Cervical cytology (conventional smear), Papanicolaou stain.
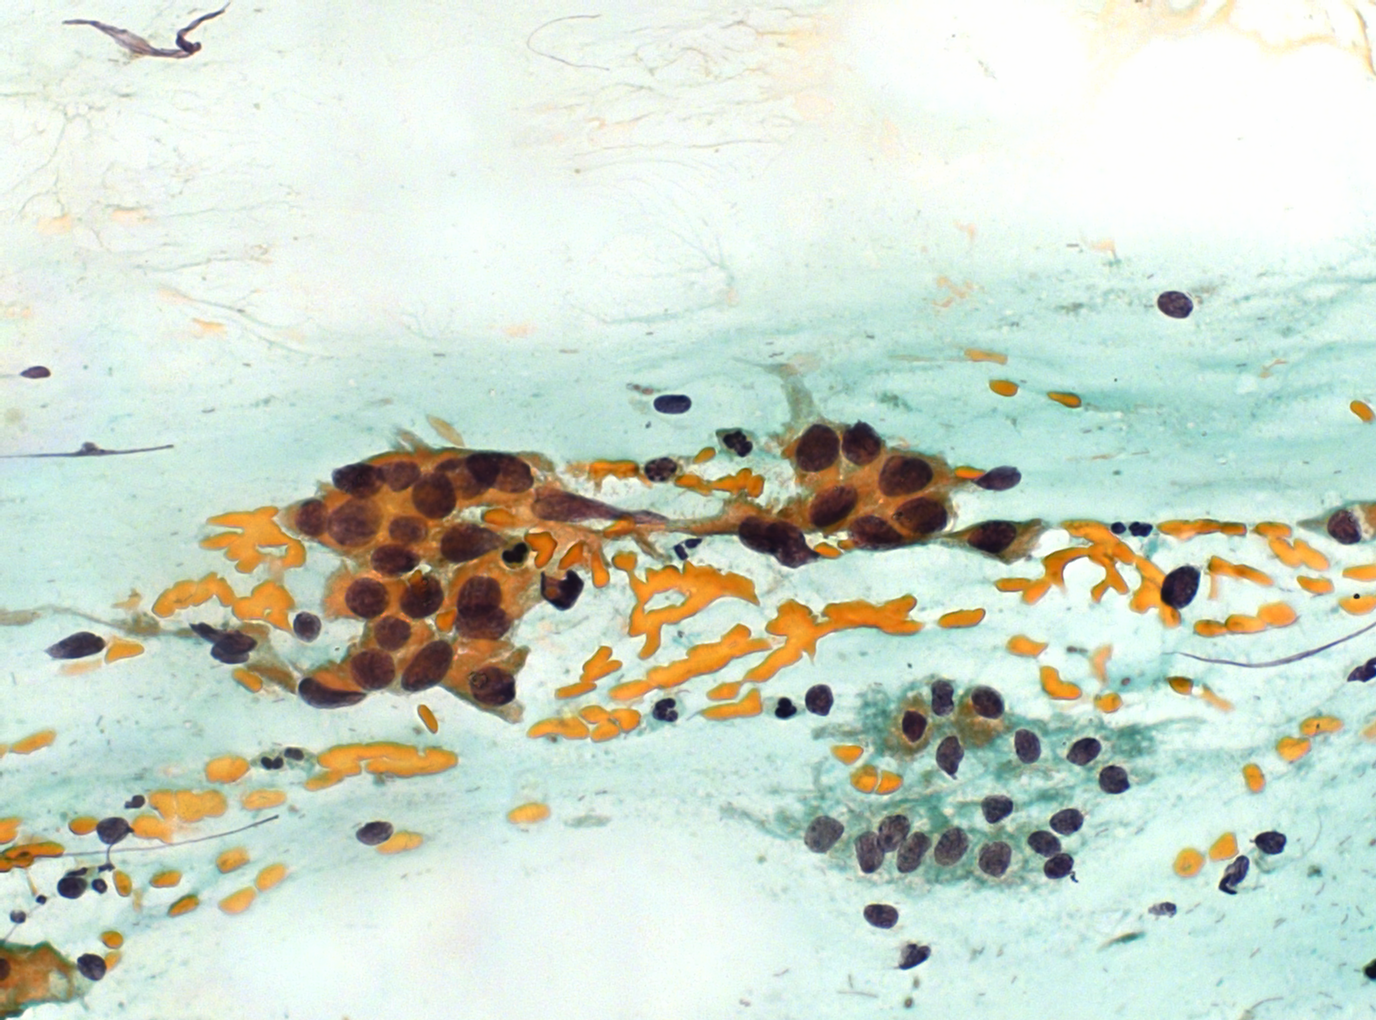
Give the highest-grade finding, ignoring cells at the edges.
High-grade range, ASC-H to squamous cell carcinoma.
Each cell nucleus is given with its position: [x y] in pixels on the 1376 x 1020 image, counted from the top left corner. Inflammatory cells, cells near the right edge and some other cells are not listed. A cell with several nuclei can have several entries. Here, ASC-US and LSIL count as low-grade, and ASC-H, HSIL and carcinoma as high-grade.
High-grade squamous abnormality (ASC-H, HSIL or carcinoma): [867 440]; [819 443]; [497 465]; [397 469]; [1002 475]; [908 478]; [462 479]; [362 482]; [423 497]; [832 500]; [558 504]; [922 512]; [315 513]; [358 523]; [874 528]; [997 530]; [758 532]; [467 538]; [793 543]; [1181 585]; [475 592]; [420 593]; [364 595]; [484 617]; [394 628]; [223 638]; [233 650]; [433 663]; [374 664]; [495 690]; [328 692]; [942 701]; [983 704]; [914 727]
Negative (NILM): [1025 745]; [1089 749]; [1115 781]; [995 803]; [1063 818]; [893 823]; [822 835]; [1044 841]; [910 844]; [949 846]; [867 851]; [997 854]; [1058 865]
Listed nuclei by grade: 34 high-grade and 13 NILM.